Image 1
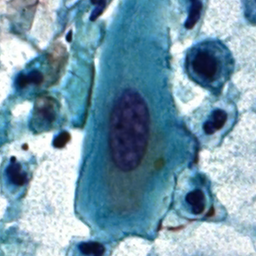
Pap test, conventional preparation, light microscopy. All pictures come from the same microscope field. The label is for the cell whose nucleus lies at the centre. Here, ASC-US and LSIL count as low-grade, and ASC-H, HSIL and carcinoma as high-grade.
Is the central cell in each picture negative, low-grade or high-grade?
Classified as low-grade.
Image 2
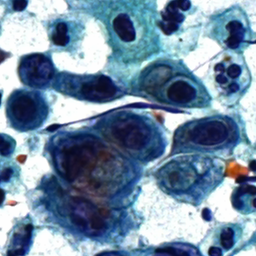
Classified as high-grade range, ASC-H to squamous cell carcinoma.
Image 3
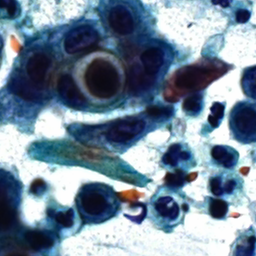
High-grade range, ASC-H to squamous cell carcinoma.
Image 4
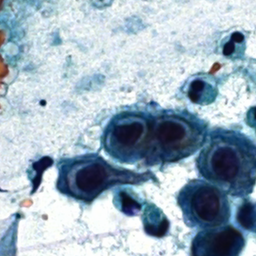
Interpretation: high-grade range, ASC-H to squamous cell carcinoma.